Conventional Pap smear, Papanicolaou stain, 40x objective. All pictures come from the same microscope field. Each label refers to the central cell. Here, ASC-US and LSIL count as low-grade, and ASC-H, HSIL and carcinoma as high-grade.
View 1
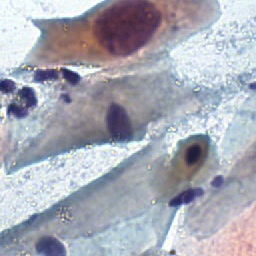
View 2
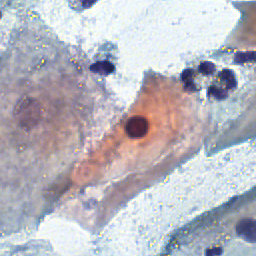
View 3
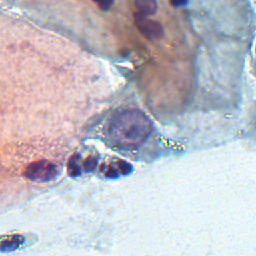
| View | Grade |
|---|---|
| 1 | negative for intraepithelial lesion or malignancy (NILM) |
| 2 | negative for intraepithelial lesion or malignancy (NILM) |
| 3 | negative for intraepithelial lesion or malignancy (NILM) |